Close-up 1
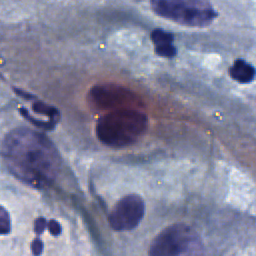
Pap test, conventional preparation, light microscopy.
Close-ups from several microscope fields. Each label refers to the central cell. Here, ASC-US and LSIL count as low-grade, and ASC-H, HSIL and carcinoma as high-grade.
{"grade": "low-grade"}
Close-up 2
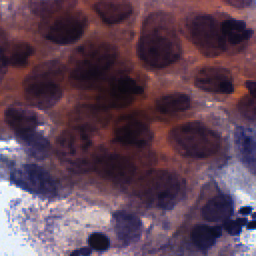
{"grade": "high-grade"}
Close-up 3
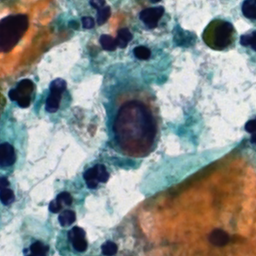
{"grade": "high-grade"}